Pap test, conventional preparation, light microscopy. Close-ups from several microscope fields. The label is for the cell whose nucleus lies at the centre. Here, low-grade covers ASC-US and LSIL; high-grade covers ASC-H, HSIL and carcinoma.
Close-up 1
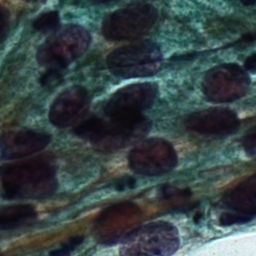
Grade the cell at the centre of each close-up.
Read as high-grade squamous abnormality (ASC-H, HSIL or carcinoma).
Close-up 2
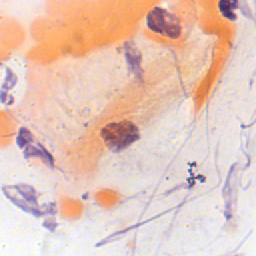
Classified as negative for intraepithelial lesion or malignancy (NILM).
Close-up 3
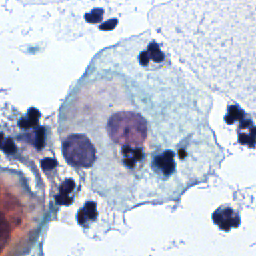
Seen here: negative for intraepithelial lesion or malignancy (NILM).
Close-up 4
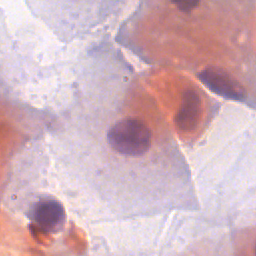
Classified as negative for intraepithelial lesion or malignancy (NILM).
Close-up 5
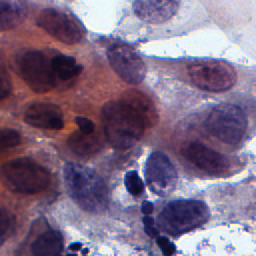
Classified as high-grade squamous abnormality (ASC-H, HSIL or carcinoma).
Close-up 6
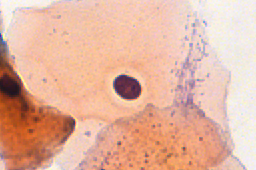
Negative for intraepithelial lesion or malignancy (NILM).
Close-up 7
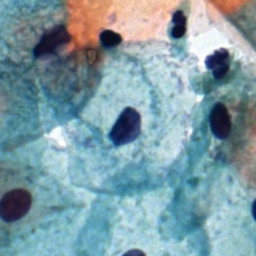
Seen here: negative for intraepithelial lesion or malignancy (NILM).
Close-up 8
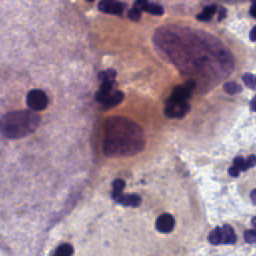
Classified as low-grade.